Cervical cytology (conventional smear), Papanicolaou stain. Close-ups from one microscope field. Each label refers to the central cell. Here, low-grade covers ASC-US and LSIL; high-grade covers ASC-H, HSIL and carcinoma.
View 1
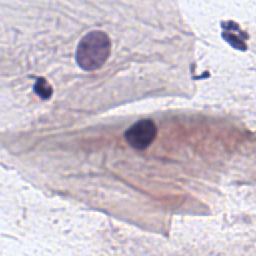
Interpretation: NILM.
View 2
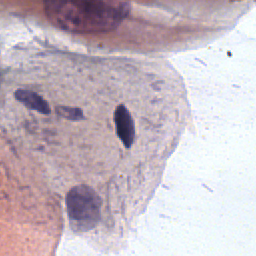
NILM.